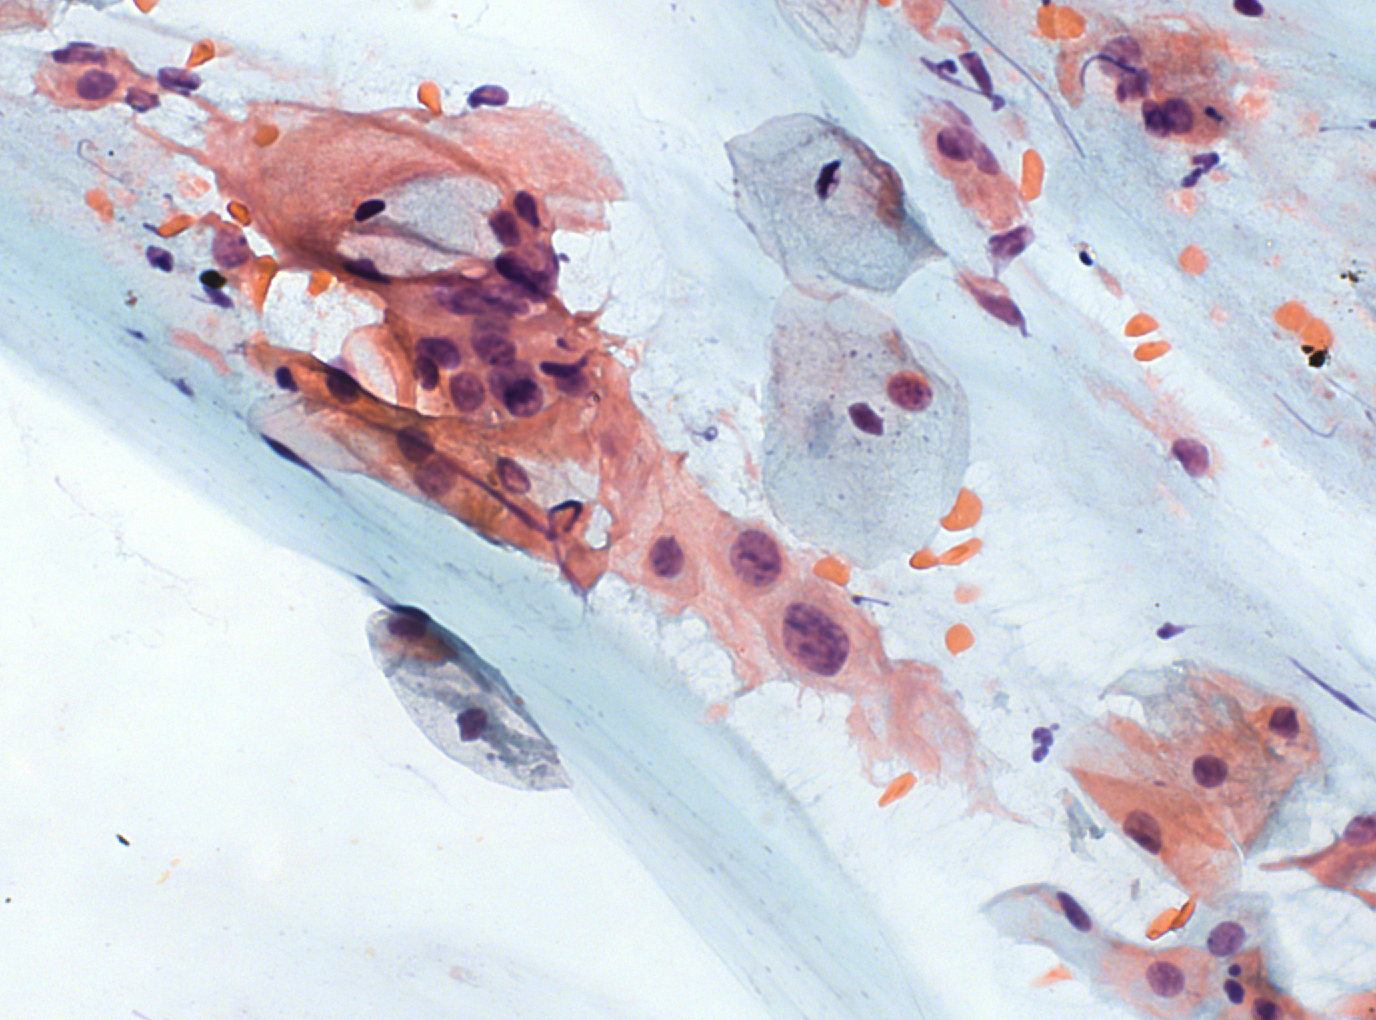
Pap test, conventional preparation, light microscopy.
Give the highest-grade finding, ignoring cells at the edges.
Low-grade (ASC-US or LSIL).
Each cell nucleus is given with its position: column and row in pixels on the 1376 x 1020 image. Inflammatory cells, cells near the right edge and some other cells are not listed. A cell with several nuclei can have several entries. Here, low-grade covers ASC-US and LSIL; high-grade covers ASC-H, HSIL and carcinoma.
Low-grade (ASC-US or LSIL): column 757, row 554; column 812, row 649
Negative (NILM): column 92, row 52; column 1123, row 52; column 99, row 80; column 177, row 83; column 144, row 99; column 1160, row 109; column 1184, row 112; column 968, row 144; column 987, row 165; column 827, row 179; column 379, row 207; column 522, row 208; column 504, row 220; column 238, row 245; column 365, row 265; column 470, row 284; column 518, row 306; column 498, row 321; column 497, row 335; column 440, row 346; column 432, row 368; column 512, row 371; column 568, row 376; column 477, row 383; column 339, row 384; column 915, row 385; column 520, row 388; column 868, row 420; column 424, row 433; column 438, row 475; column 663, row 557; column 409, row 629; column 467, row 729; column 1218, row 777; column 1152, row 824; column 1085, row 919; column 1222, row 934; column 1165, row 975